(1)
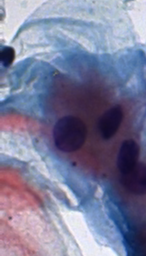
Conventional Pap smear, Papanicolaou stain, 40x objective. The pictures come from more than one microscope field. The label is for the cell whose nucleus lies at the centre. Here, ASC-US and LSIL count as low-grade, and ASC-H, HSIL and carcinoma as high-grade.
{"grade": "NILM"}
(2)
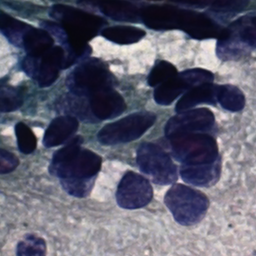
{"grade": "high-grade"}